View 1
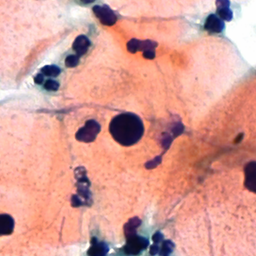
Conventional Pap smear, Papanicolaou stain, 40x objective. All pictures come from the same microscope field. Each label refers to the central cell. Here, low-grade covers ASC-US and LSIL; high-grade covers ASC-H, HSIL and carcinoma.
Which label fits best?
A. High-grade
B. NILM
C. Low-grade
C. Low-grade
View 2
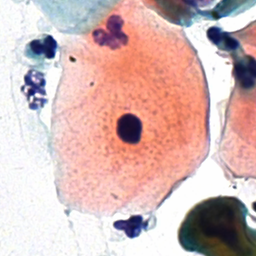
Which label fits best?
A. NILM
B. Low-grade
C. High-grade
A. NILM